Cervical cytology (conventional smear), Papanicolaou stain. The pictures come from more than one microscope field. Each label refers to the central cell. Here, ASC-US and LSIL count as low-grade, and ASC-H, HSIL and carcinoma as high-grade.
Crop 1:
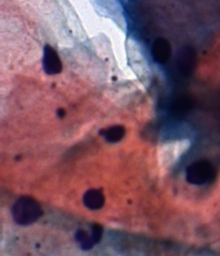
Seen here: negative (NILM).
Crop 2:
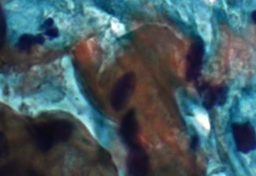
Interpretation: negative (NILM).